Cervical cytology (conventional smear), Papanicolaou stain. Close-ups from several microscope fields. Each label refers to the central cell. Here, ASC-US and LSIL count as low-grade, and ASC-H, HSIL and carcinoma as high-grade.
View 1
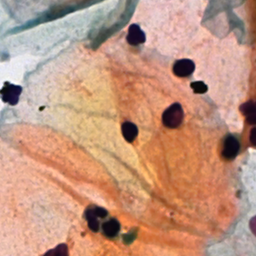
{"grade": "NILM"}
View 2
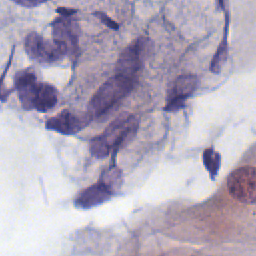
{"grade": "NILM"}
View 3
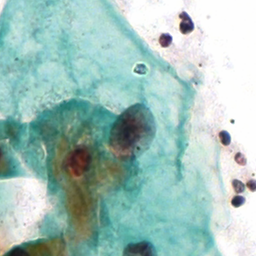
{"grade": "NILM"}
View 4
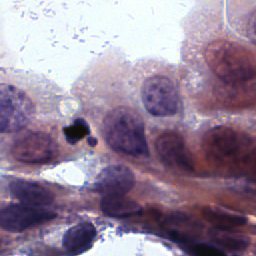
{"grade": "high-grade"}
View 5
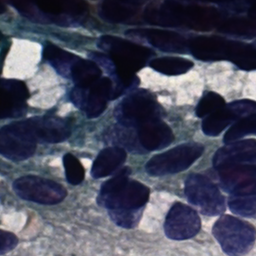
{"grade": "high-grade"}
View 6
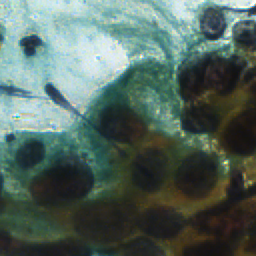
{"grade": "high-grade"}